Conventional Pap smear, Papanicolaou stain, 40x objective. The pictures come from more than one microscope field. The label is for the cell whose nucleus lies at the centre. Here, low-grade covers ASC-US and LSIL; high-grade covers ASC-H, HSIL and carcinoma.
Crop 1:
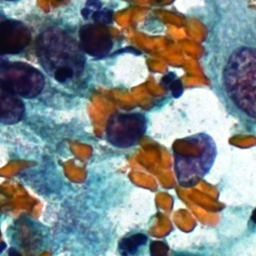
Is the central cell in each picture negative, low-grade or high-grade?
Seen here: high-grade range, ASC-H to squamous cell carcinoma.
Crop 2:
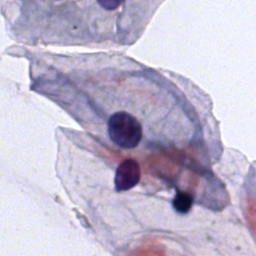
Classified as negative (NILM).
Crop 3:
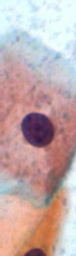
Seen here: negative (NILM).
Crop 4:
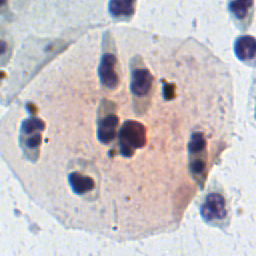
Classified as negative (NILM).